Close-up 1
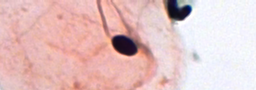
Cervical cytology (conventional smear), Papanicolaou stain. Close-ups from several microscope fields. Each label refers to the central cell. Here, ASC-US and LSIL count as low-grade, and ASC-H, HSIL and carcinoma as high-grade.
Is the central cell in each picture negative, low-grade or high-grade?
Classified as negative for intraepithelial lesion or malignancy (NILM).
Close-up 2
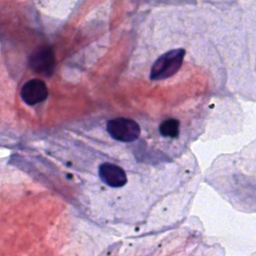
Interpretation: negative for intraepithelial lesion or malignancy (NILM).
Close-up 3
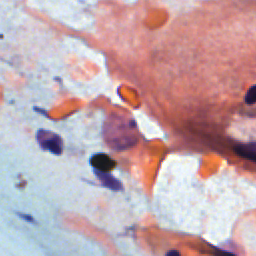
Interpretation: negative for intraepithelial lesion or malignancy (NILM).
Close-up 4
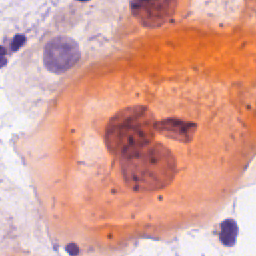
Seen here: atypical or low-grade squamous change (ASC-US or LSIL).
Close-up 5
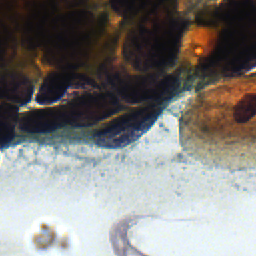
Read as high-grade (ASC-H or worse).